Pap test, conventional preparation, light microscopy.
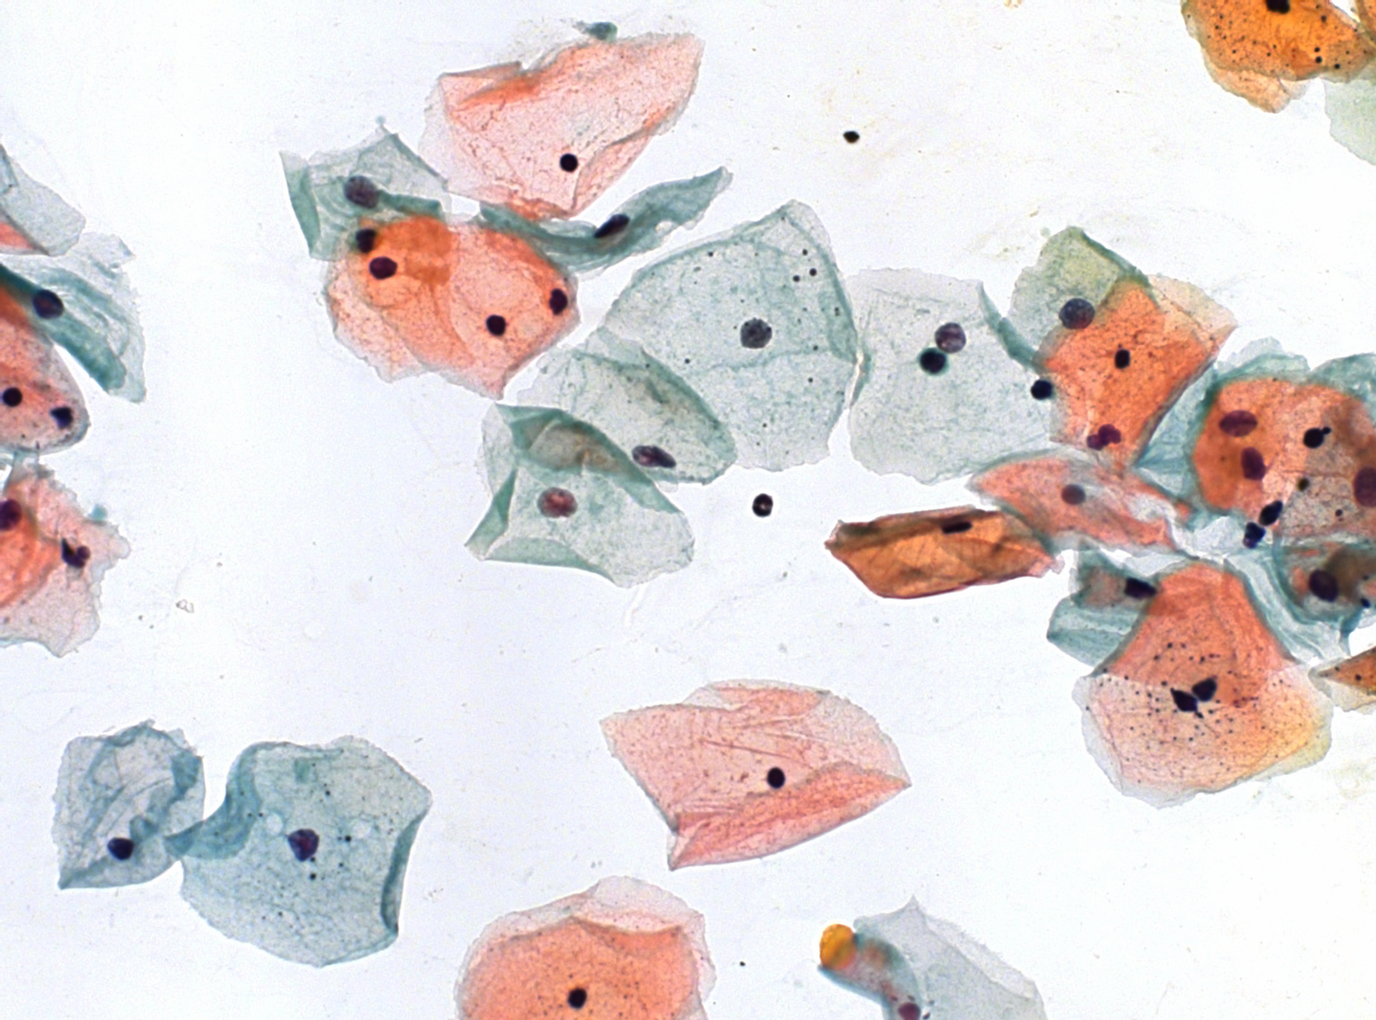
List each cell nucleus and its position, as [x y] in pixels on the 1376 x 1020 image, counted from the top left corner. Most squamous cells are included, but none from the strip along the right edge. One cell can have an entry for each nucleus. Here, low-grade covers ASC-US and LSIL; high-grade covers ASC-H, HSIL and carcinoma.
NILM: [572 161]; [364 188]; [616 225]; [385 269]; [47 306]; [1078 308]; [498 324]; [756 330]; [951 336]; [1125 357]; [13 398]; [1244 422]; [654 453]; [1255 461]; [1076 496]; [561 501]; [9 515]; [961 523]; [1255 535]; [1141 592]; [1207 686]; [1186 700]; [774 775]; [307 839]; [120 850]; [578 994]
Most severe finding listed: negative (NILM).